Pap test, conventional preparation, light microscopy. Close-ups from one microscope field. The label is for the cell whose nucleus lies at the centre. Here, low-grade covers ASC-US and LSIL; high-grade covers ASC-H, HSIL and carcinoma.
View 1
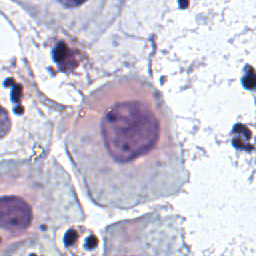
Interpretation: low-grade (ASC-US or LSIL).
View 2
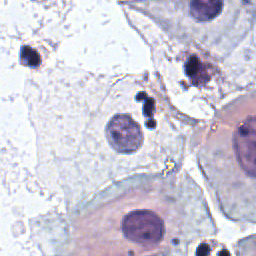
Interpretation: negative (NILM).
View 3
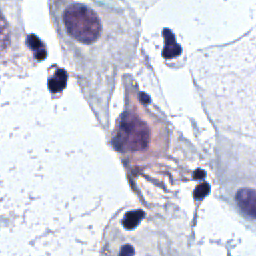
Negative (NILM).
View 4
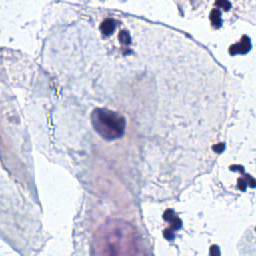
Interpretation: negative (NILM).